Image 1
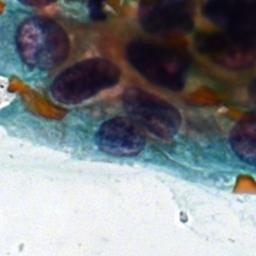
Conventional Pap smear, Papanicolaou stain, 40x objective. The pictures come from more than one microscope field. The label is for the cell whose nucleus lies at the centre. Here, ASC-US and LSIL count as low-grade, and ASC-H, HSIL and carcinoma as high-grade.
Seen here: high-grade.
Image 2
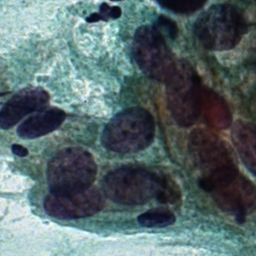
High-grade.
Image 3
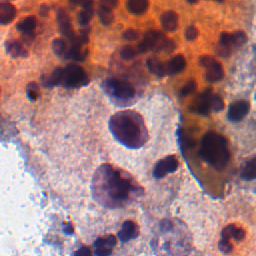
Interpretation: negative for intraepithelial lesion or malignancy (NILM).
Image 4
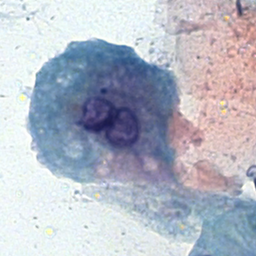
Classified as low-grade.
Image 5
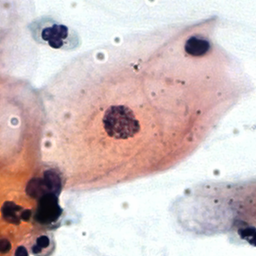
Read as negative for intraepithelial lesion or malignancy (NILM).
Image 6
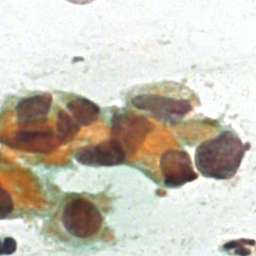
Read as high-grade.